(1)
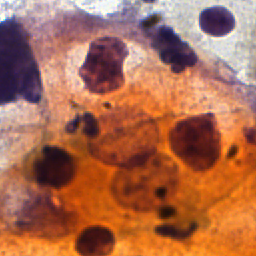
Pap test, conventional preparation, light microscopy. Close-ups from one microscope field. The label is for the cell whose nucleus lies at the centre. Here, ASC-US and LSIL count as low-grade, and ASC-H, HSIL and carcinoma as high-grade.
Low-grade range, ASC-US to LSIL.
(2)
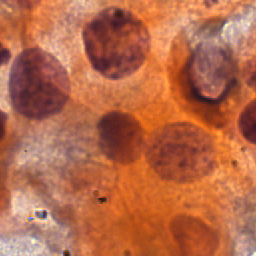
Low-grade range, ASC-US to LSIL.
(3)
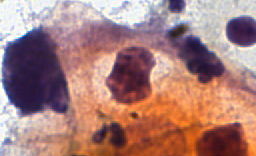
Low-grade range, ASC-US to LSIL.
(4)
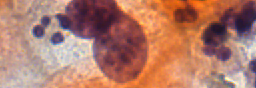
Interpretation: low-grade range, ASC-US to LSIL.
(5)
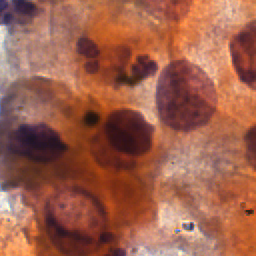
Read as low-grade range, ASC-US to LSIL.
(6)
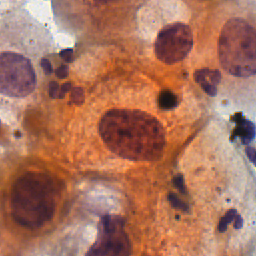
Read as low-grade range, ASC-US to LSIL.